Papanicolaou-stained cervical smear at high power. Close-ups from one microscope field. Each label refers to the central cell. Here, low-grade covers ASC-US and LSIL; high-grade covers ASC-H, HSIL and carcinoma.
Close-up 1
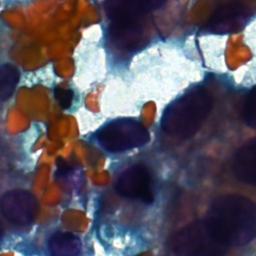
{"grade": "high-grade"}
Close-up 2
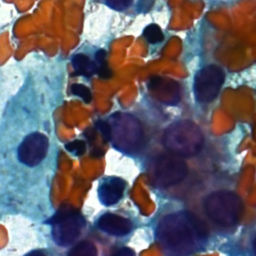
{"grade": "high-grade"}